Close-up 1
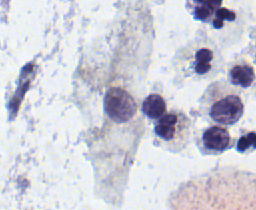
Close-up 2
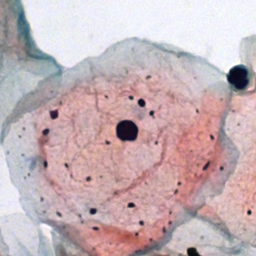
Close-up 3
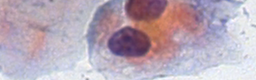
Papanicolaou-stained cervical smear at high power.
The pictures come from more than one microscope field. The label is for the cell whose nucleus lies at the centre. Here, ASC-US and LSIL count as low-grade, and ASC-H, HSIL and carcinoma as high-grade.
Close-up 1: negative (NILM)
Close-up 2: negative (NILM)
Close-up 3: negative (NILM)